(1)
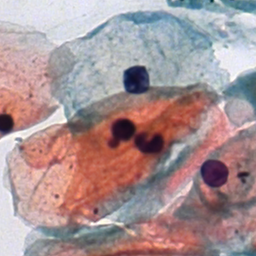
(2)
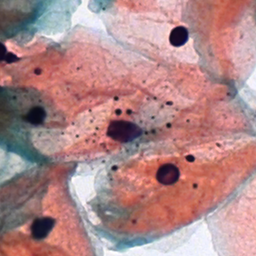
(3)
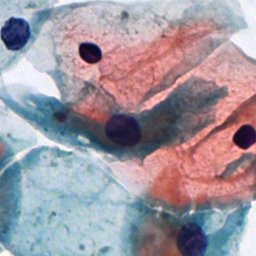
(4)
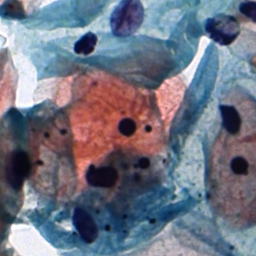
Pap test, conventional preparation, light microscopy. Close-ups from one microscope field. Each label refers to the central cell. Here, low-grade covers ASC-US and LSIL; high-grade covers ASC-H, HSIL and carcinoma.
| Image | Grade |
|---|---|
| 1 | negative (NILM) |
| 2 | negative (NILM) |
| 3 | negative (NILM) |
| 4 | negative (NILM) |